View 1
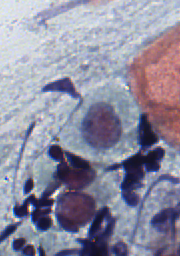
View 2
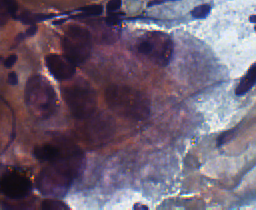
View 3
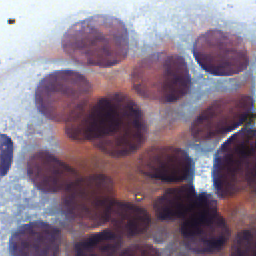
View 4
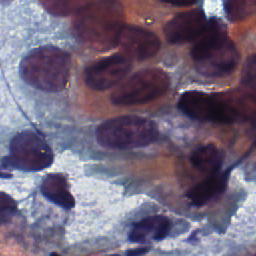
Papanicolaou-stained cervical smear at high power.
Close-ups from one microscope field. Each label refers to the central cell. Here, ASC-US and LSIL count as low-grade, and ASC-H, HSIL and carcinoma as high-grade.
View 1: negative (NILM)
View 2: negative (NILM)
View 3: high-grade squamous abnormality (ASC-H, HSIL or carcinoma)
View 4: high-grade squamous abnormality (ASC-H, HSIL or carcinoma)